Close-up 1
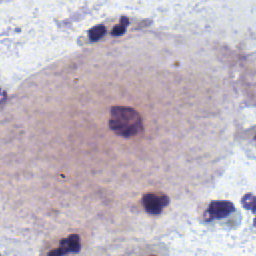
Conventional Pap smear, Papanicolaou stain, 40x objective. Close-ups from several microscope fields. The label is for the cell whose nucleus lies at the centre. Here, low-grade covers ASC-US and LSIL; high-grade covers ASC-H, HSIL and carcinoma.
Seen here: negative for intraepithelial lesion or malignancy (NILM).
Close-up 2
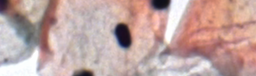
Interpretation: negative for intraepithelial lesion or malignancy (NILM).
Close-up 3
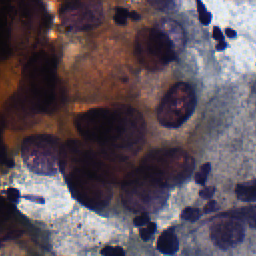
Read as high-grade.
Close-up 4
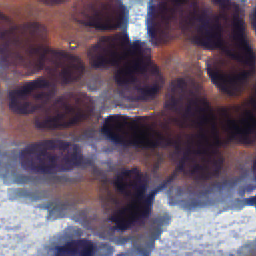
Interpretation: high-grade.
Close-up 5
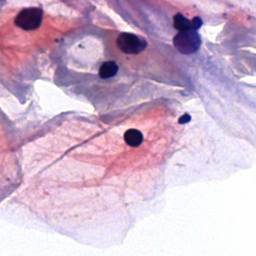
Read as negative for intraepithelial lesion or malignancy (NILM).